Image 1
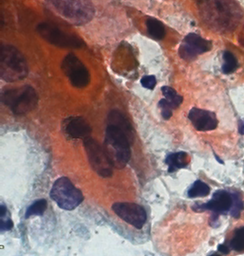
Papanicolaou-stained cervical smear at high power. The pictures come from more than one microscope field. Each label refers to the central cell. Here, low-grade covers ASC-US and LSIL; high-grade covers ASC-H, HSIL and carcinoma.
Grade: atypical or low-grade squamous change (ASC-US or LSIL)
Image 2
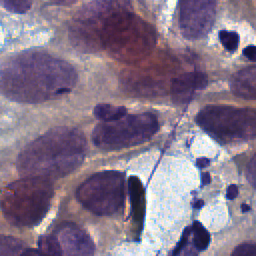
Grade: high-grade squamous abnormality (ASC-H, HSIL or carcinoma)
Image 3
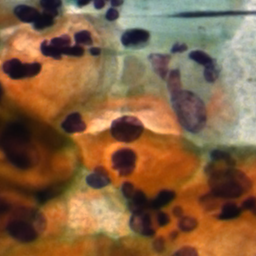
Grade: NILM
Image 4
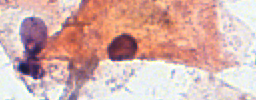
Grade: NILM